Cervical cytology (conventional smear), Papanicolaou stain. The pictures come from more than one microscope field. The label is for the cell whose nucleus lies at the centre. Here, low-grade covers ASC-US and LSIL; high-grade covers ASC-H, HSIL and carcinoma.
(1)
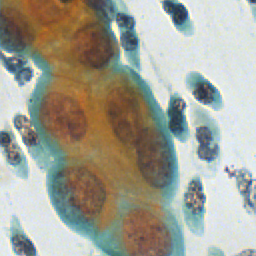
Grade: high-grade range, ASC-H to squamous cell carcinoma
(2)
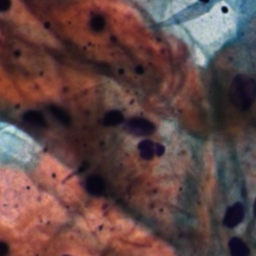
Grade: negative (NILM)
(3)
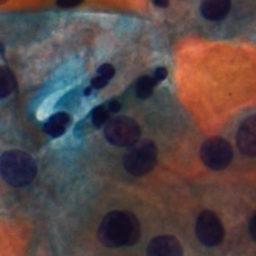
Grade: negative (NILM)
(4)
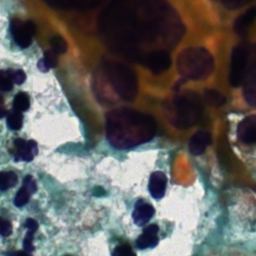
Grade: high-grade range, ASC-H to squamous cell carcinoma
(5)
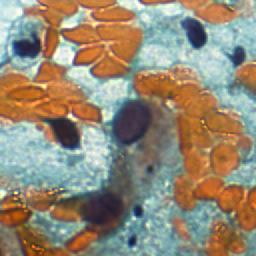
Grade: negative (NILM)